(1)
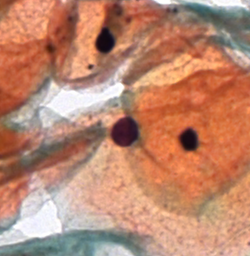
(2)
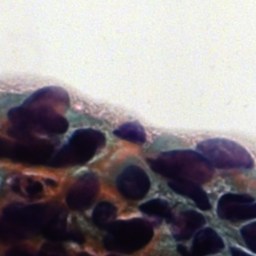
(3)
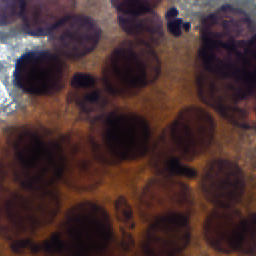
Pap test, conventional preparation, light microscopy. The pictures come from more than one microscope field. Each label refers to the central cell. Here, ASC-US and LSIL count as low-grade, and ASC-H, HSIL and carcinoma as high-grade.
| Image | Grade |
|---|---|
| 1 | negative for intraepithelial lesion or malignancy (NILM) |
| 2 | high-grade (ASC-H or worse) |
| 3 | high-grade (ASC-H or worse) |